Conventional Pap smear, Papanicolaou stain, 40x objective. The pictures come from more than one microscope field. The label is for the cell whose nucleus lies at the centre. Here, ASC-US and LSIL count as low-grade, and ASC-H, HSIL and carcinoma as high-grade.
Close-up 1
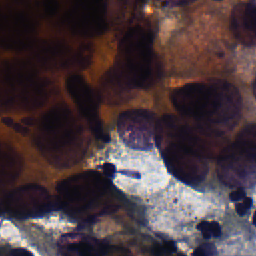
{"grade": "high-grade"}
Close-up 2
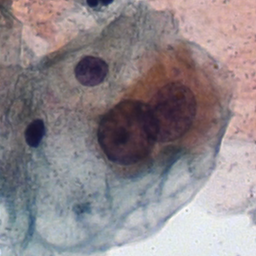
{"grade": "low-grade"}
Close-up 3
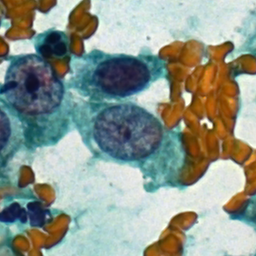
{"grade": "high-grade"}
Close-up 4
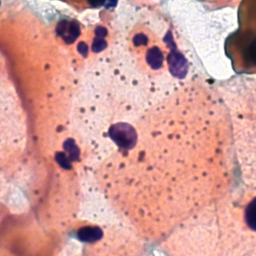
{"grade": "NILM"}